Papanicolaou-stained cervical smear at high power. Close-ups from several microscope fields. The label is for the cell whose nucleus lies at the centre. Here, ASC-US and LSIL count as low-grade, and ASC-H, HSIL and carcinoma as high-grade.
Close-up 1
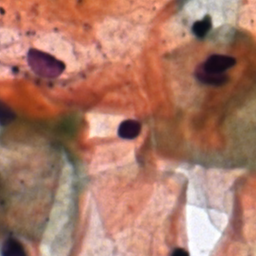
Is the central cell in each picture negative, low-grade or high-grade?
Read as negative for intraepithelial lesion or malignancy (NILM).
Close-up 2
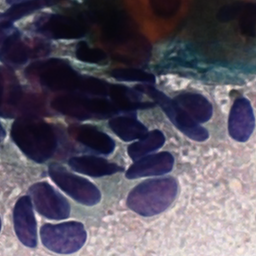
Read as high-grade squamous abnormality (ASC-H, HSIL or carcinoma).
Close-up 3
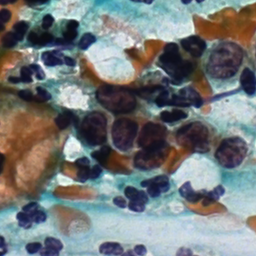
High-grade squamous abnormality (ASC-H, HSIL or carcinoma).
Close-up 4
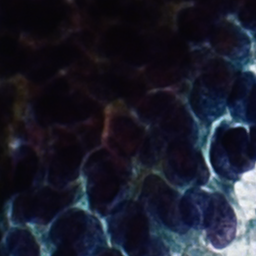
Interpretation: high-grade squamous abnormality (ASC-H, HSIL or carcinoma).
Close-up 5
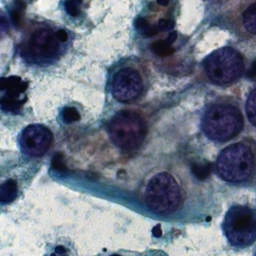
Classified as high-grade squamous abnormality (ASC-H, HSIL or carcinoma).